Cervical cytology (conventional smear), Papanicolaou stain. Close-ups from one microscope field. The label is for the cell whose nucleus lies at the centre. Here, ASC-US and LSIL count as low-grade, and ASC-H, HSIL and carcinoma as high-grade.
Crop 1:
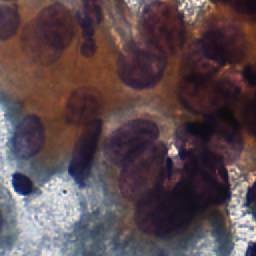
Interpretation: high-grade squamous abnormality (ASC-H, HSIL or carcinoma).
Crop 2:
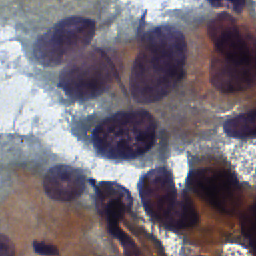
Read as high-grade squamous abnormality (ASC-H, HSIL or carcinoma).
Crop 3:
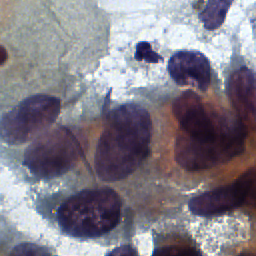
Seen here: high-grade squamous abnormality (ASC-H, HSIL or carcinoma).
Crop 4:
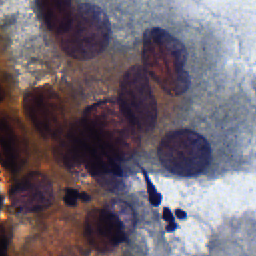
Seen here: high-grade squamous abnormality (ASC-H, HSIL or carcinoma).
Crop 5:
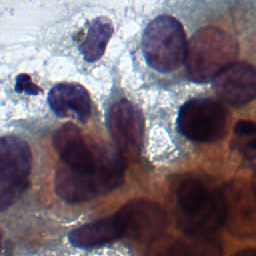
Interpretation: high-grade squamous abnormality (ASC-H, HSIL or carcinoma).
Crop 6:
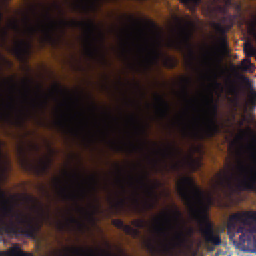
Interpretation: high-grade squamous abnormality (ASC-H, HSIL or carcinoma).
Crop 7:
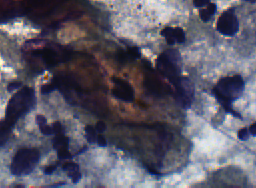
Read as negative (NILM).
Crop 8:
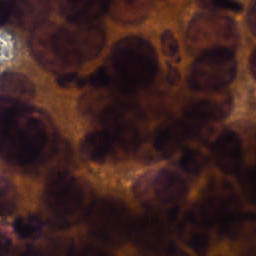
Classified as high-grade squamous abnormality (ASC-H, HSIL or carcinoma).